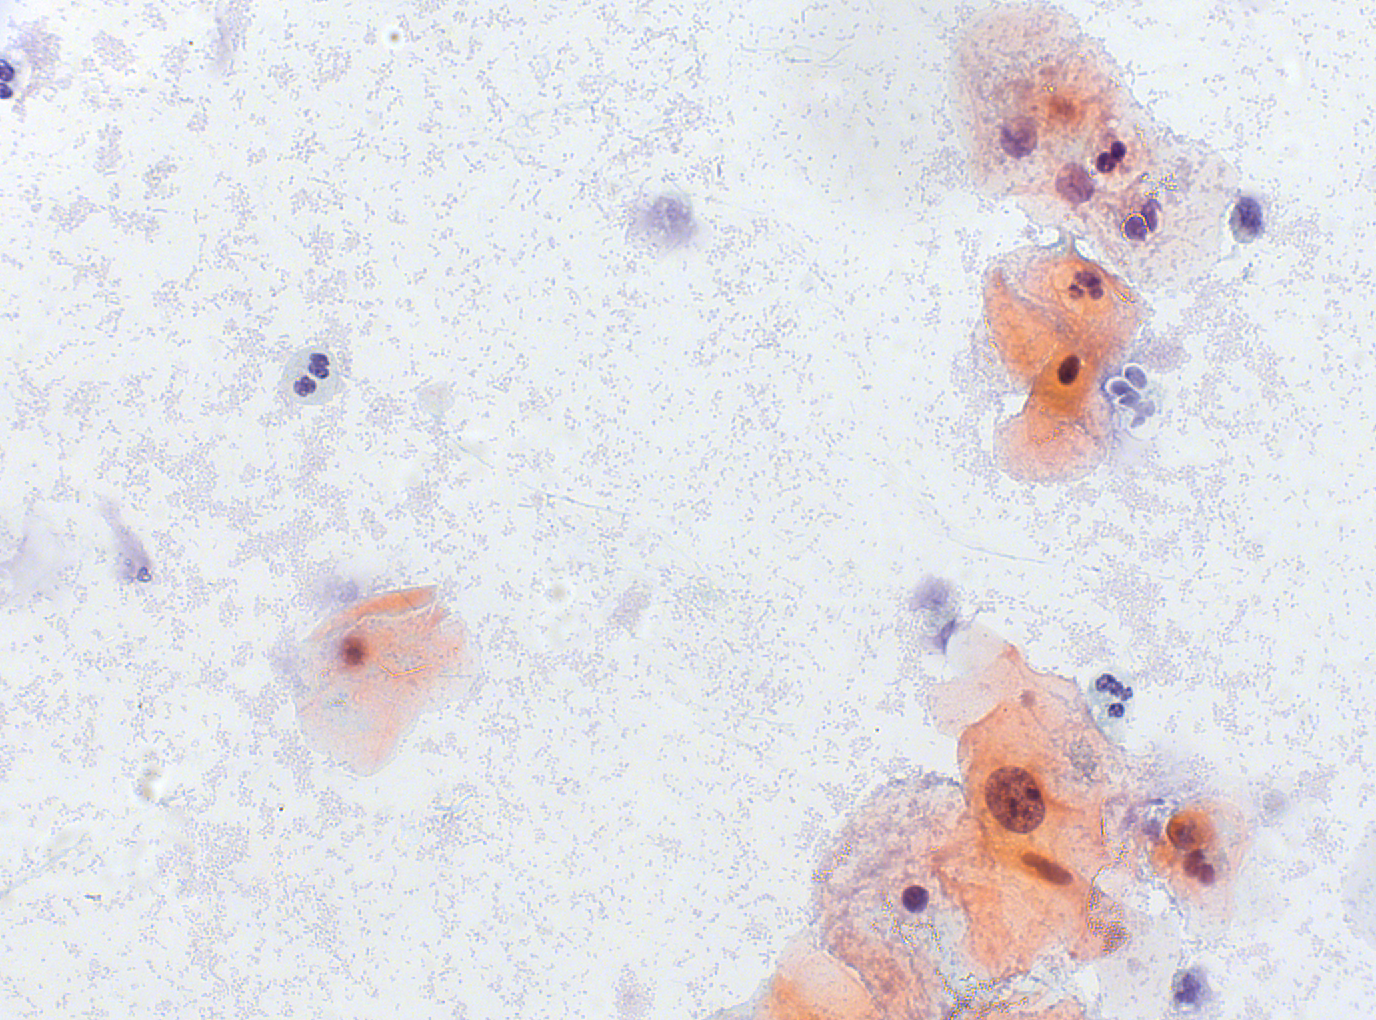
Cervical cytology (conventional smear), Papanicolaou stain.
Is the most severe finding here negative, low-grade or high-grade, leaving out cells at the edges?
Low-grade (ASC-US or LSIL).
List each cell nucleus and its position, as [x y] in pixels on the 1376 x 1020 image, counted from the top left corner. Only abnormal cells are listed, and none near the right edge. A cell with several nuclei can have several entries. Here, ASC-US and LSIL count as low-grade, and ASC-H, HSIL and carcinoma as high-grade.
Atypical or low-grade squamous change (ASC-US or LSIL) at [1020 800]